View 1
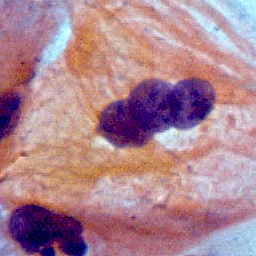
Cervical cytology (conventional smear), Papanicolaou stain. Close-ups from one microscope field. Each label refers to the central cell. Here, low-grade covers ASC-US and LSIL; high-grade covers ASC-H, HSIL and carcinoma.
{"grade": "low-grade"}
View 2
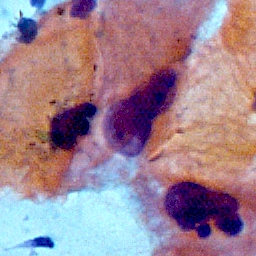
{"grade": "low-grade"}
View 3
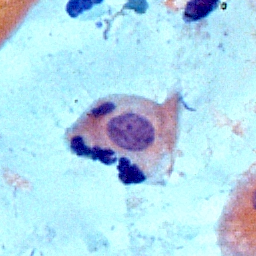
{"grade": "NILM"}
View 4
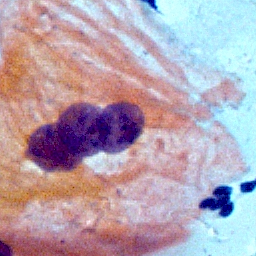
{"grade": "low-grade"}